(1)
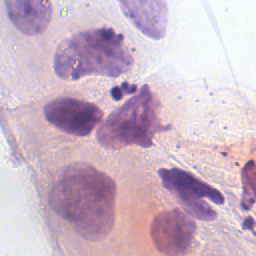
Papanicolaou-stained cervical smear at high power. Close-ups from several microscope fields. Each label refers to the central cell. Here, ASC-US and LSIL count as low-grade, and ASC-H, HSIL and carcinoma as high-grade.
Low-grade range, ASC-US to LSIL.
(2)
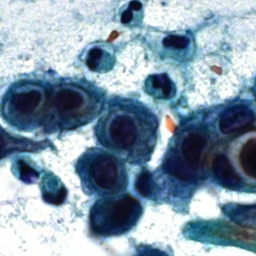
Read as high-grade range, ASC-H to squamous cell carcinoma.
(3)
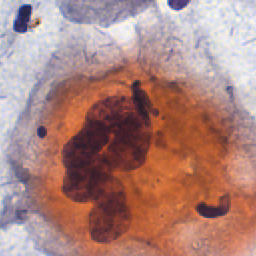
Seen here: low-grade range, ASC-US to LSIL.
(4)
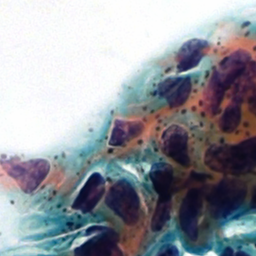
Classified as high-grade range, ASC-H to squamous cell carcinoma.
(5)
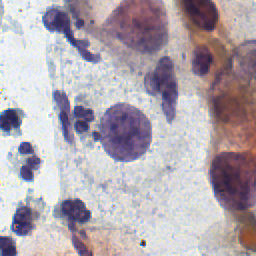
Seen here: low-grade range, ASC-US to LSIL.
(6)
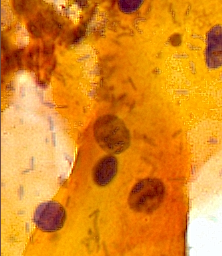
Seen here: NILM.